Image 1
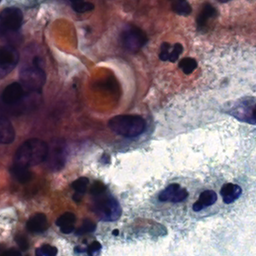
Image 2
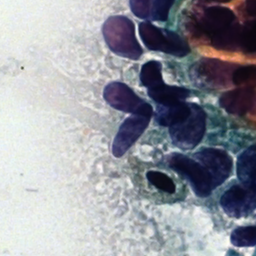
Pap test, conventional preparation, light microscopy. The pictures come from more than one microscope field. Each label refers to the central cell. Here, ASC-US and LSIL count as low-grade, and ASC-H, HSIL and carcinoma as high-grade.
Image 1: high-grade range, ASC-H to squamous cell carcinoma
Image 2: high-grade range, ASC-H to squamous cell carcinoma